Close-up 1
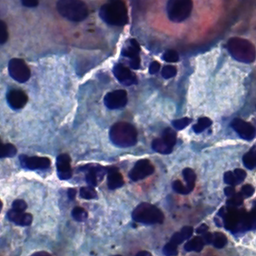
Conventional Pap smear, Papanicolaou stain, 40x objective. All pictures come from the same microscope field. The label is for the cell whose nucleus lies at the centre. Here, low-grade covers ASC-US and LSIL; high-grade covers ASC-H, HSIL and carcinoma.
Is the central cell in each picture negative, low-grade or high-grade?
Read as negative for intraepithelial lesion or malignancy (NILM).
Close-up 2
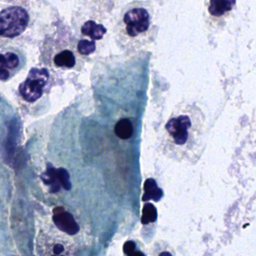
Negative for intraepithelial lesion or malignancy (NILM).
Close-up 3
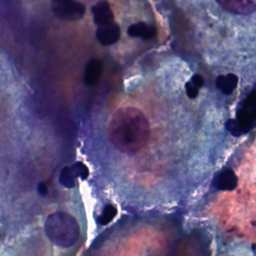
Interpretation: negative for intraepithelial lesion or malignancy (NILM).
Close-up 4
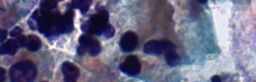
Negative for intraepithelial lesion or malignancy (NILM).
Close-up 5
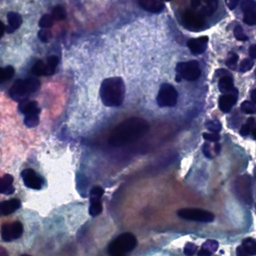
Interpretation: negative for intraepithelial lesion or malignancy (NILM).
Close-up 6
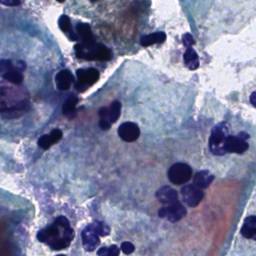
Negative for intraepithelial lesion or malignancy (NILM).
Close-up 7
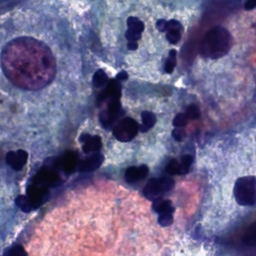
Negative for intraepithelial lesion or malignancy (NILM).
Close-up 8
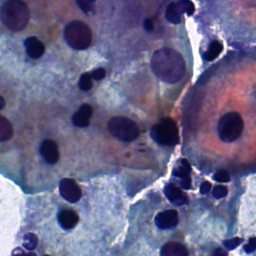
Classified as negative for intraepithelial lesion or malignancy (NILM).